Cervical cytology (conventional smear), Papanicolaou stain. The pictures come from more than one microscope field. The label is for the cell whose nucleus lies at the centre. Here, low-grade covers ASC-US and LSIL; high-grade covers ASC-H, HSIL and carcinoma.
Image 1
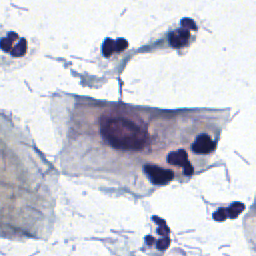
Seen here: negative for intraepithelial lesion or malignancy (NILM).
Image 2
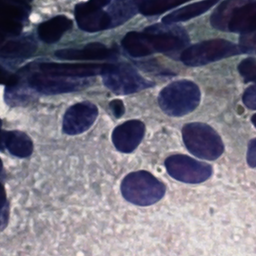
High-grade squamous abnormality (ASC-H, HSIL or carcinoma).